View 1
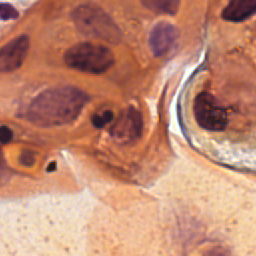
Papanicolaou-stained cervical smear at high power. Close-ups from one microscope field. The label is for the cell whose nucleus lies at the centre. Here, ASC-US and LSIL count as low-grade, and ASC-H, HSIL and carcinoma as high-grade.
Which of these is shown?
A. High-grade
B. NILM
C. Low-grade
C. Low-grade
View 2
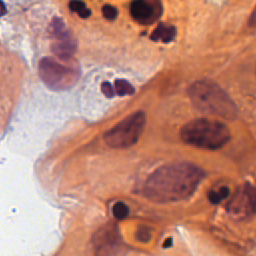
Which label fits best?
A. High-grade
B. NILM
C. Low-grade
C. Low-grade